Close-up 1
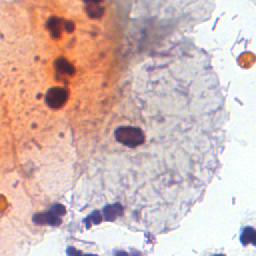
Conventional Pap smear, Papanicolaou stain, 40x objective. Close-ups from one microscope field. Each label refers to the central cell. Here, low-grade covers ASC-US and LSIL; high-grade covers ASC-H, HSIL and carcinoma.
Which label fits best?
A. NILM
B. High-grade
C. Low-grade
A. NILM
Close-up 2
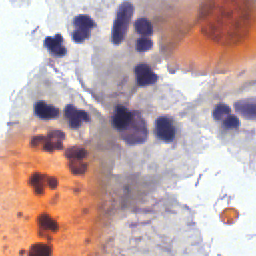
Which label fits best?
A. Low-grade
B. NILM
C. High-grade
B. NILM